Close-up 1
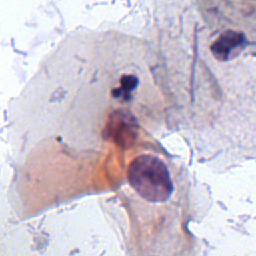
Cervical cytology (conventional smear), Papanicolaou stain.
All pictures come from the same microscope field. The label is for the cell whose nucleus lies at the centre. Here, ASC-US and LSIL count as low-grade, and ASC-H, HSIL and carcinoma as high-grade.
Grade: negative for intraepithelial lesion or malignancy (NILM)
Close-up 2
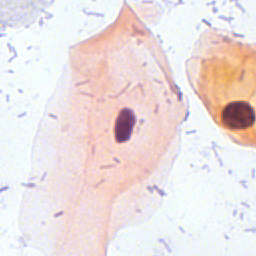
Grade: negative for intraepithelial lesion or malignancy (NILM)
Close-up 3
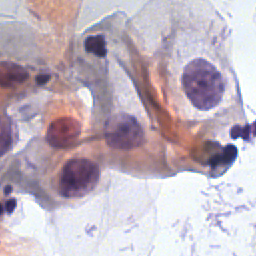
Grade: low-grade (ASC-US or LSIL)
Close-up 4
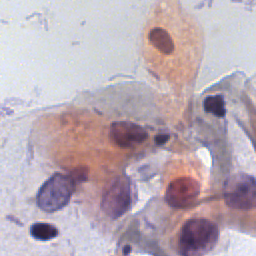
Grade: low-grade (ASC-US or LSIL)
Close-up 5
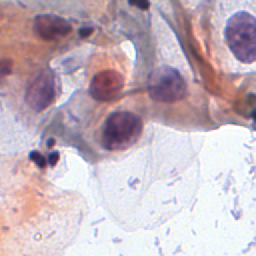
Grade: low-grade (ASC-US or LSIL)